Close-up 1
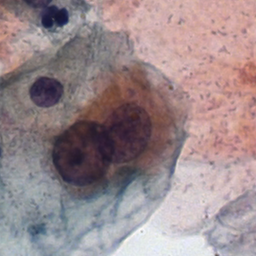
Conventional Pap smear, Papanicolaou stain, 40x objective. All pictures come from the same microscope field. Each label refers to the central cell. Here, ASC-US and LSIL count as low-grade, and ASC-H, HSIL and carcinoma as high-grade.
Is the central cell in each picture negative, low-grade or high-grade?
Seen here: low-grade (ASC-US or LSIL).
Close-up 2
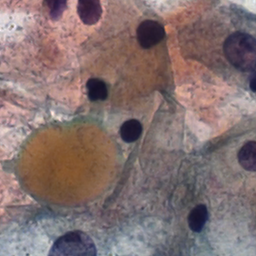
Negative for intraepithelial lesion or malignancy (NILM).
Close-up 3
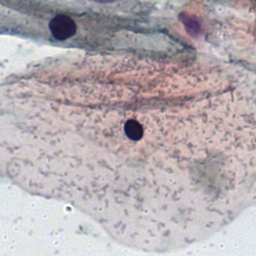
Classified as negative for intraepithelial lesion or malignancy (NILM).
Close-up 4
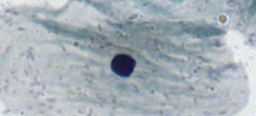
Interpretation: negative for intraepithelial lesion or malignancy (NILM).
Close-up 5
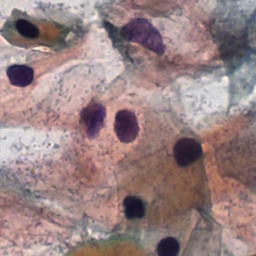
Read as negative for intraepithelial lesion or malignancy (NILM).
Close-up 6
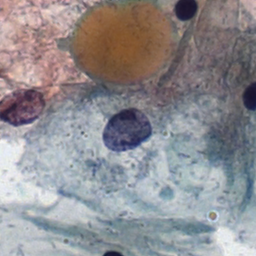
Low-grade (ASC-US or LSIL).
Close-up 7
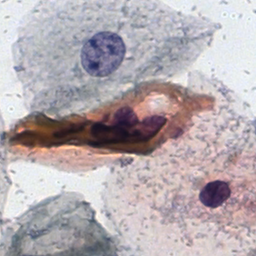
Interpretation: low-grade (ASC-US or LSIL).
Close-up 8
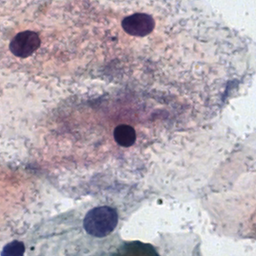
Negative for intraepithelial lesion or malignancy (NILM).